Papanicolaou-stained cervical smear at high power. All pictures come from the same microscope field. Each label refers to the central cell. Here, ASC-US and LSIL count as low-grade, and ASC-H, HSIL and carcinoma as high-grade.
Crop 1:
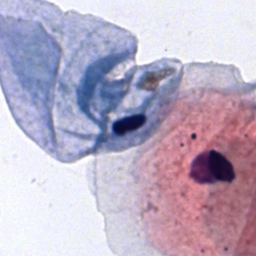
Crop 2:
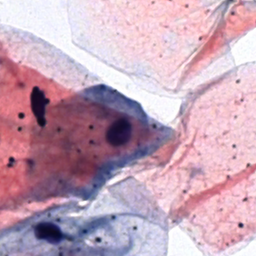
Crop 1: negative (NILM)
Crop 2: negative (NILM)